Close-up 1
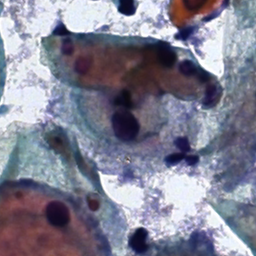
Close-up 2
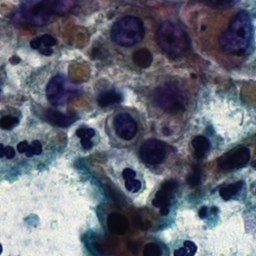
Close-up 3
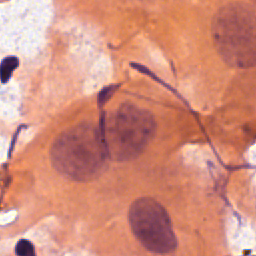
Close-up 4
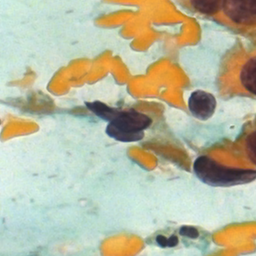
Pap test, conventional preparation, light microscopy.
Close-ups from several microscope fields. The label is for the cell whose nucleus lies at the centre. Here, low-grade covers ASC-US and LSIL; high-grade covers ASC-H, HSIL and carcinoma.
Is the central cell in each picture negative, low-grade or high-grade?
Close-up 1: NILM
Close-up 2: high-grade range, ASC-H to squamous cell carcinoma
Close-up 3: atypical or low-grade squamous change (ASC-US or LSIL)
Close-up 4: high-grade range, ASC-H to squamous cell carcinoma